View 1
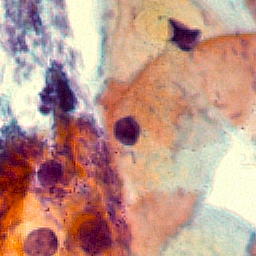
Cervical cytology (conventional smear), Papanicolaou stain.
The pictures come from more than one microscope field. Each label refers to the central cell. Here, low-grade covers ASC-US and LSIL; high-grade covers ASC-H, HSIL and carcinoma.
{"grade": "NILM"}
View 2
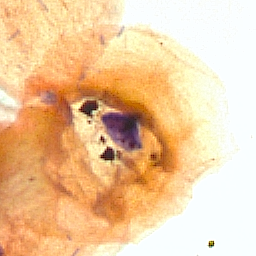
{"grade": "low-grade"}
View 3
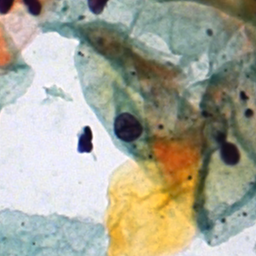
{"grade": "NILM"}